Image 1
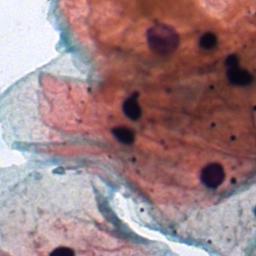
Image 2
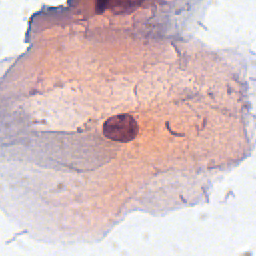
Pap test, conventional preparation, light microscopy.
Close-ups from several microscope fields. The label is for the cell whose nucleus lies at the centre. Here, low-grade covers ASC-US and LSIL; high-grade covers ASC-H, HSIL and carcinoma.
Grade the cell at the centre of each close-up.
Image 1: negative (NILM)
Image 2: negative (NILM)